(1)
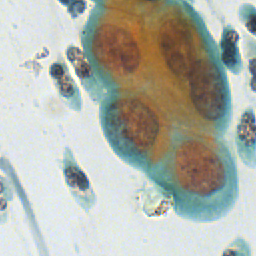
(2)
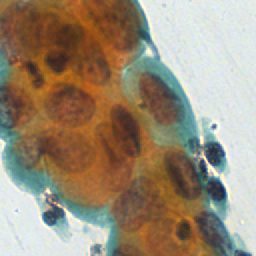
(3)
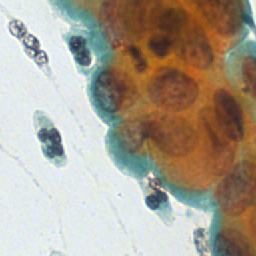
Cervical cytology (conventional smear), Papanicolaou stain.
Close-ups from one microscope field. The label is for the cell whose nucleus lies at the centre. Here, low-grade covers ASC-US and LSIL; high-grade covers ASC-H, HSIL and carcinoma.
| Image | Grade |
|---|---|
| 1 | high-grade |
| 2 | high-grade |
| 3 | NILM |